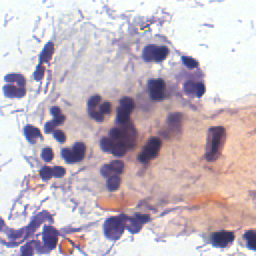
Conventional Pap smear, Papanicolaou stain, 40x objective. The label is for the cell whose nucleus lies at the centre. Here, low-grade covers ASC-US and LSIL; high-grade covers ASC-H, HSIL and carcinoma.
Interpretation: negative for intraepithelial lesion or malignancy (NILM).